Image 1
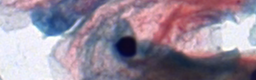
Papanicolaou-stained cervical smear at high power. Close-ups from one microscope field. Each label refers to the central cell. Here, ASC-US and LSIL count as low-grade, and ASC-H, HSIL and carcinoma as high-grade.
Negative for intraepithelial lesion or malignancy (NILM).
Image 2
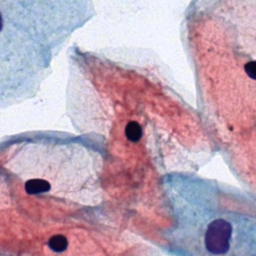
Read as negative for intraepithelial lesion or malignancy (NILM).
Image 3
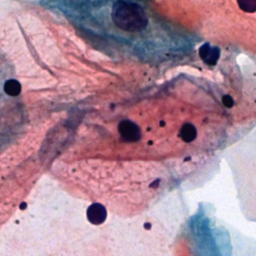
Read as negative for intraepithelial lesion or malignancy (NILM).
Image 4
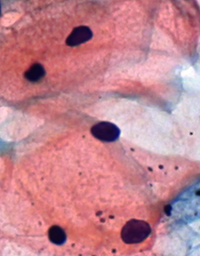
Negative for intraepithelial lesion or malignancy (NILM).
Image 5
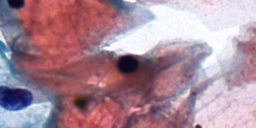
Read as negative for intraepithelial lesion or malignancy (NILM).